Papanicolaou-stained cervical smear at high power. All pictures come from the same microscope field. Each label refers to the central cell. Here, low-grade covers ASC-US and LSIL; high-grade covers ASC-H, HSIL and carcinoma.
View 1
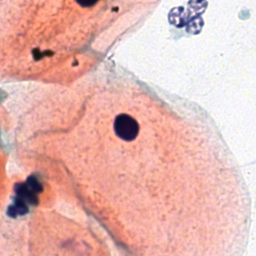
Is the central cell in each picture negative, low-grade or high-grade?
Read as negative for intraepithelial lesion or malignancy (NILM).
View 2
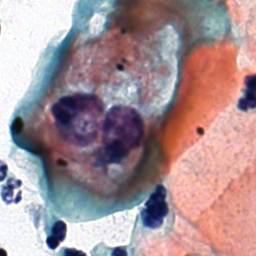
Read as low-grade.
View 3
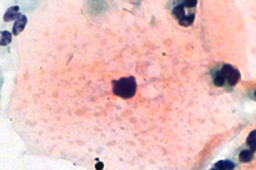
Seen here: negative for intraepithelial lesion or malignancy (NILM).
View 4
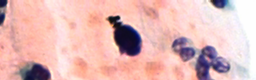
Seen here: low-grade.
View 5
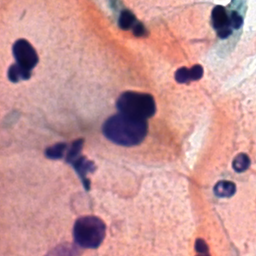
Classified as low-grade.
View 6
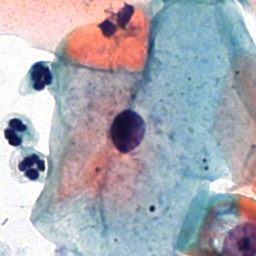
Classified as negative for intraepithelial lesion or malignancy (NILM).